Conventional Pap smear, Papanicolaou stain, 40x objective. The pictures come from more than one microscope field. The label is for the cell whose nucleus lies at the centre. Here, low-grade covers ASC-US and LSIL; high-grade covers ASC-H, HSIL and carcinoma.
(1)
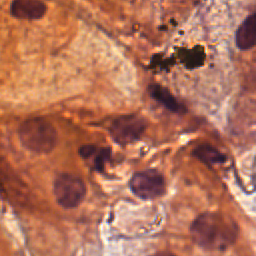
{"grade": "NILM"}
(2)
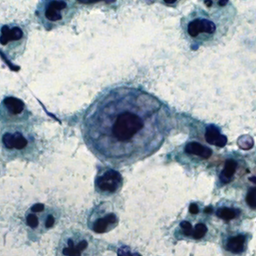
{"grade": "low-grade"}
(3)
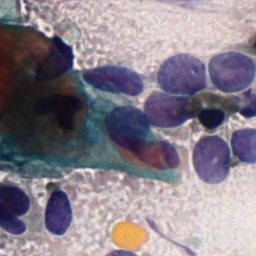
{"grade": "high-grade"}